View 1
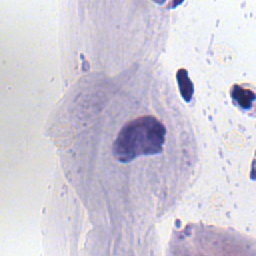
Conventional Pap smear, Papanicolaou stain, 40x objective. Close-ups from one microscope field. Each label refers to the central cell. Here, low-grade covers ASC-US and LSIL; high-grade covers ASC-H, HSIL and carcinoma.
Read as low-grade.
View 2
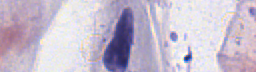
Read as low-grade.
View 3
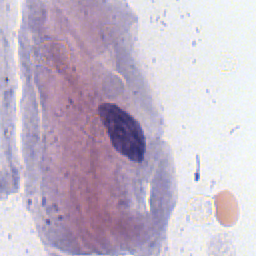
Classified as low-grade.
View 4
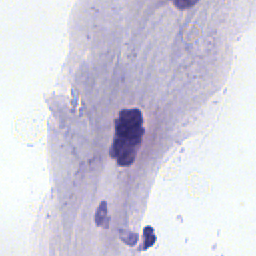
Read as low-grade.
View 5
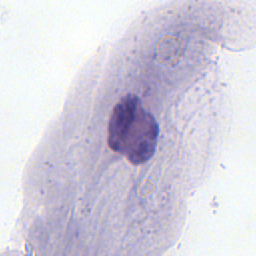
Classified as low-grade.